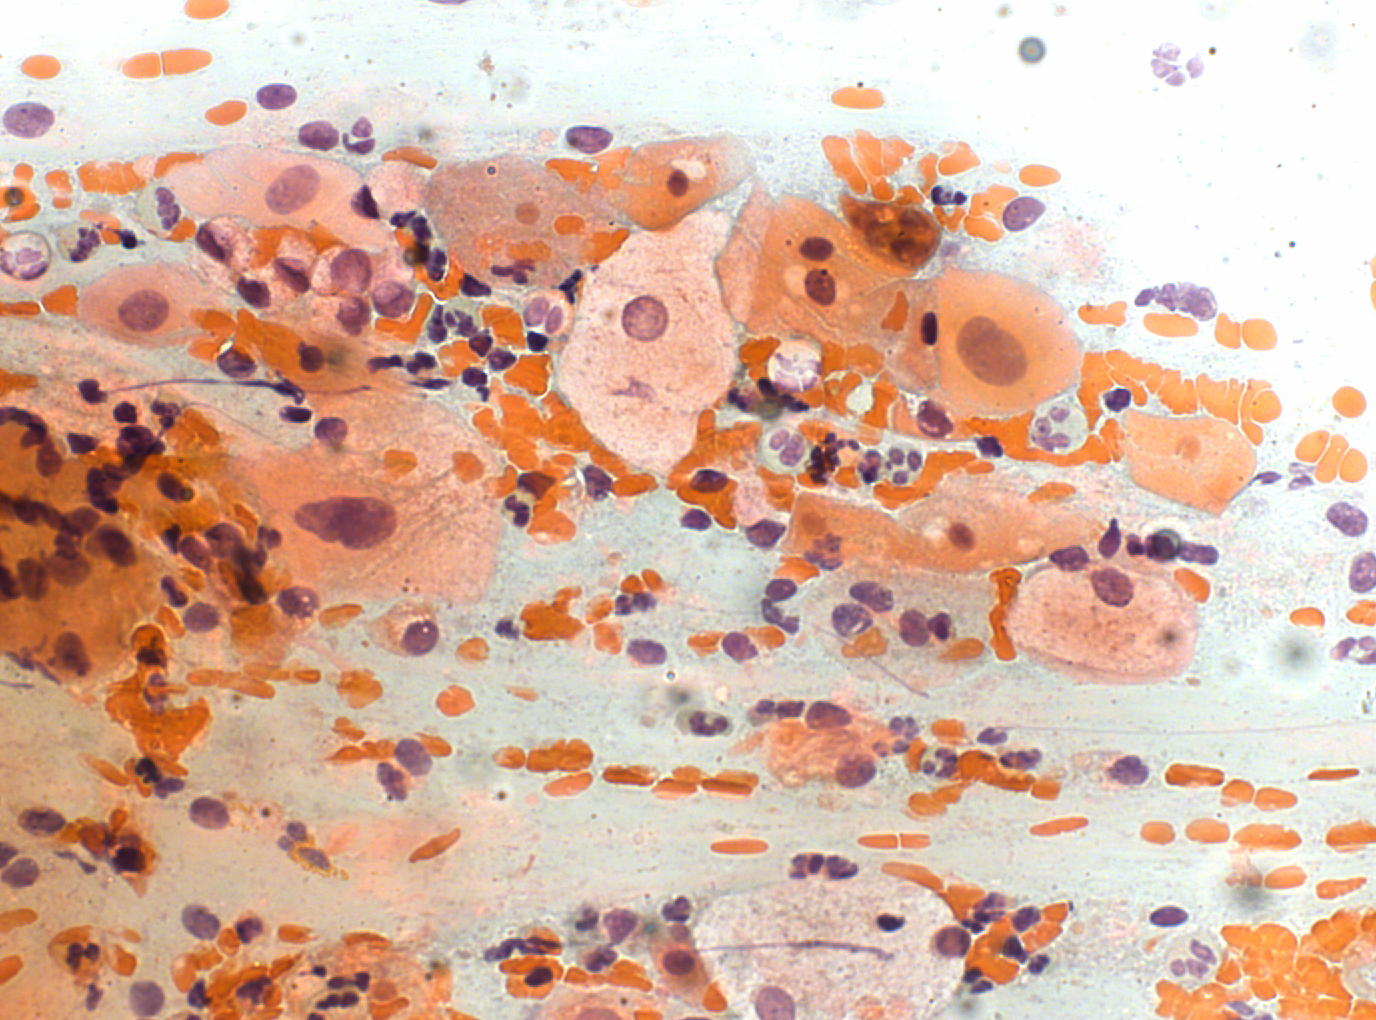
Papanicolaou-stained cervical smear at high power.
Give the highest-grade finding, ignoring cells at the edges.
Low-grade (ASC-US or LSIL).
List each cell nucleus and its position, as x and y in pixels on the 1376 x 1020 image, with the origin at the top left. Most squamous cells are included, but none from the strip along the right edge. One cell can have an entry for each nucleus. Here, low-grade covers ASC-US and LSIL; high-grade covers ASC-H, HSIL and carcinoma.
Low-grade range, ASC-US to LSIL: x=289, y=184; x=972, y=330; x=1008, y=356; x=322, y=518; x=373, y=519
Negative (NILM): x=674, y=184; x=217, y=239; x=817, y=245; x=303, y=263; x=354, y=265; x=259, y=280; x=818, y=284; x=389, y=295; x=148, y=300; x=367, y=309; x=648, y=320; x=307, y=354; x=329, y=430; x=44, y=455; x=168, y=481; x=77, y=515; x=962, y=536; x=228, y=544; x=119, y=545; x=198, y=556; x=72, y=564; x=39, y=585; x=1112, y=586; x=304, y=592; x=200, y=616; x=919, y=626; x=72, y=635; x=422, y=637; x=832, y=716; x=857, y=770; x=882, y=920; x=685, y=960; x=765, y=1003
Listed nuclei by grade: 33 NILM and 5 low-grade.